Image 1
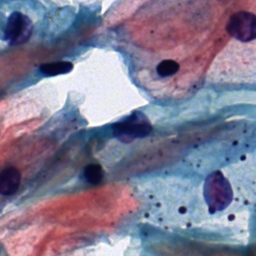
Pap test, conventional preparation, light microscopy.
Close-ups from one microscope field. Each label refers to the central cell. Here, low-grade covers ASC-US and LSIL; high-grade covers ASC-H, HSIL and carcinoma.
Grade: NILM
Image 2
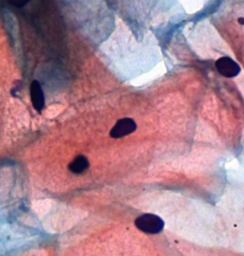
Grade: NILM
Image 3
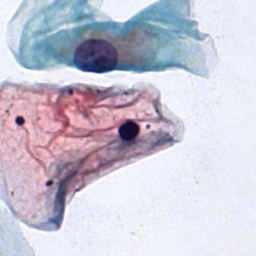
Grade: NILM
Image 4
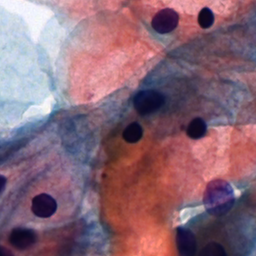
Grade: NILM
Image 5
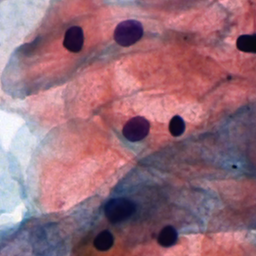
Grade: NILM